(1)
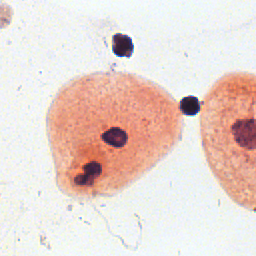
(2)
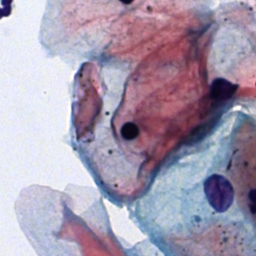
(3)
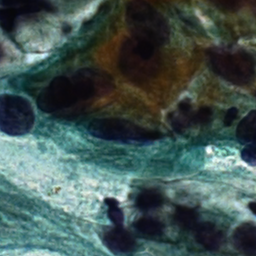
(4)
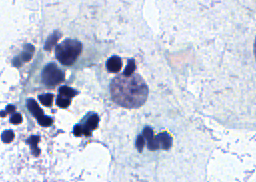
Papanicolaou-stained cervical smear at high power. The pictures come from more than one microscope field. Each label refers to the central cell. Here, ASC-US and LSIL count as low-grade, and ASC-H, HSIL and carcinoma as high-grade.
Image 1: negative (NILM)
Image 2: negative (NILM)
Image 3: high-grade squamous abnormality (ASC-H, HSIL or carcinoma)
Image 4: negative (NILM)